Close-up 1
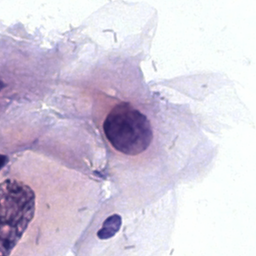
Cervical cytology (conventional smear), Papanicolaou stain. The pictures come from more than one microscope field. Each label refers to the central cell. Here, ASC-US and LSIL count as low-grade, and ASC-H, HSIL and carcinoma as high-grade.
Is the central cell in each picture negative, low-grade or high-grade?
Read as low-grade range, ASC-US to LSIL.
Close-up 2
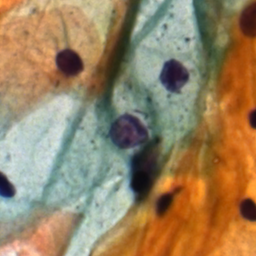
Seen here: negative (NILM).
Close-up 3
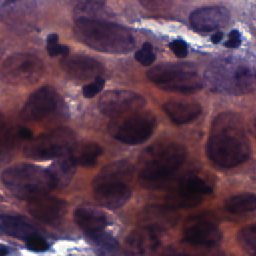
High-grade.
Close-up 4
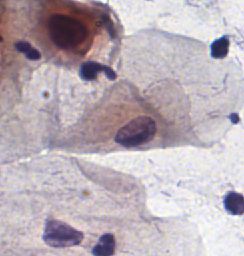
Negative (NILM).
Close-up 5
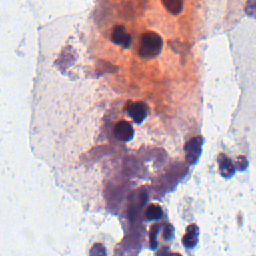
Negative (NILM).
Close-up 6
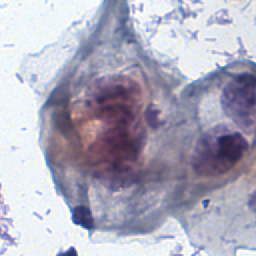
Read as low-grade range, ASC-US to LSIL.
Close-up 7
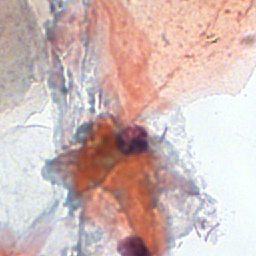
Interpretation: negative (NILM).
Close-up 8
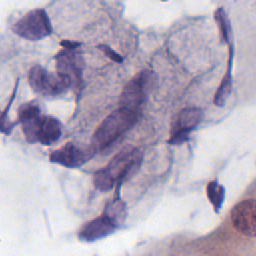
Classified as negative (NILM).